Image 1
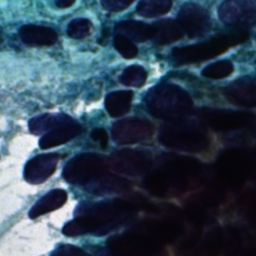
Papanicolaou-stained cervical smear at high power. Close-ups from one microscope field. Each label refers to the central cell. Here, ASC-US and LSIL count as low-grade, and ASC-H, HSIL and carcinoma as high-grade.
Interpretation: high-grade range, ASC-H to squamous cell carcinoma.
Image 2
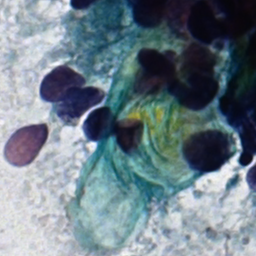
Interpretation: high-grade range, ASC-H to squamous cell carcinoma.
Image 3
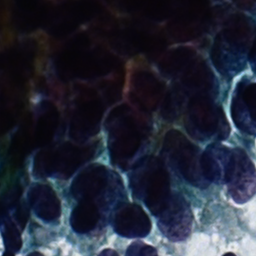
Read as high-grade range, ASC-H to squamous cell carcinoma.
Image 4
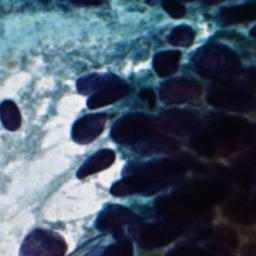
Interpretation: high-grade range, ASC-H to squamous cell carcinoma.
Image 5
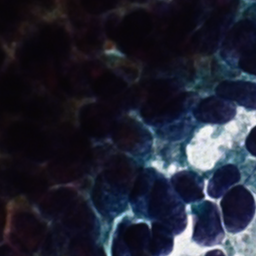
Classified as high-grade range, ASC-H to squamous cell carcinoma.
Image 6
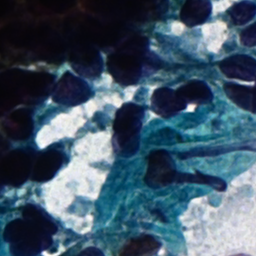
Interpretation: high-grade range, ASC-H to squamous cell carcinoma.
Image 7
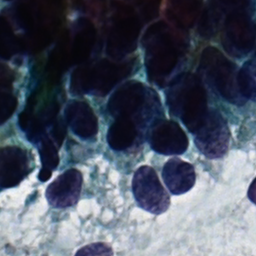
Classified as high-grade range, ASC-H to squamous cell carcinoma.
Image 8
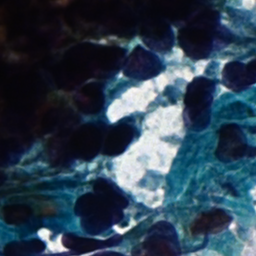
High-grade range, ASC-H to squamous cell carcinoma.